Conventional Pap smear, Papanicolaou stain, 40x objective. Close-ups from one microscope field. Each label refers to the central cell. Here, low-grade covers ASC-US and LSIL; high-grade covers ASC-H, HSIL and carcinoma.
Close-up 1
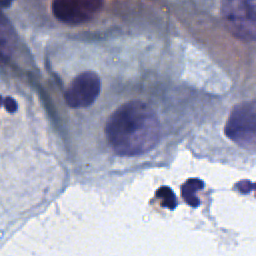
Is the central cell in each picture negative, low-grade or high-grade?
Seen here: low-grade (ASC-US or LSIL).
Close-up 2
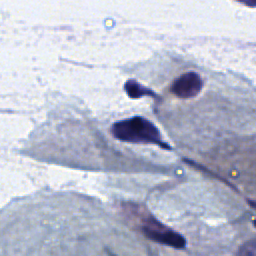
Seen here: negative for intraepithelial lesion or malignancy (NILM).
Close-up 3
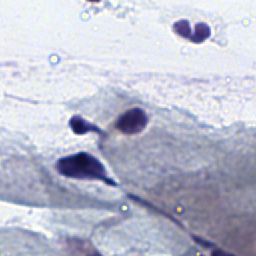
Negative for intraepithelial lesion or malignancy (NILM).
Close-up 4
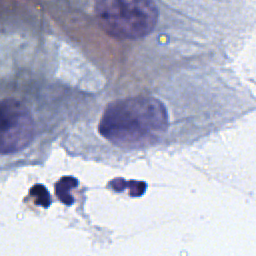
Low-grade (ASC-US or LSIL).
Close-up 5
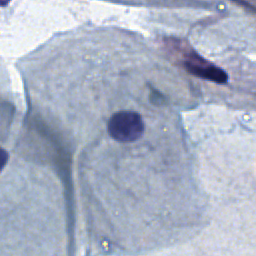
Negative for intraepithelial lesion or malignancy (NILM).
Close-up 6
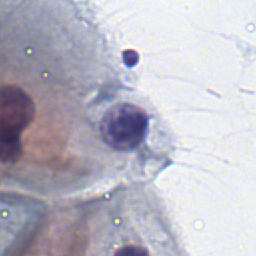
Interpretation: low-grade (ASC-US or LSIL).